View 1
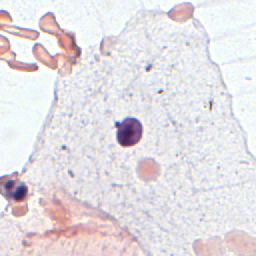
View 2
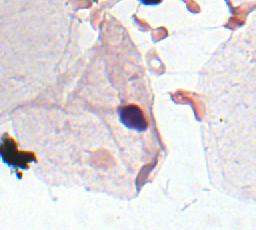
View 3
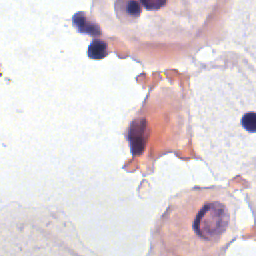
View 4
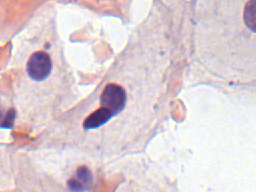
Conventional Pap smear, Papanicolaou stain, 40x objective.
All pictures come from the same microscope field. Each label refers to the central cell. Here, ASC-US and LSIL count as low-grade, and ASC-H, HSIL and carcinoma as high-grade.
{"view_1": "NILM", "view_2": "NILM", "view_3": "NILM", "view_4": "NILM"}